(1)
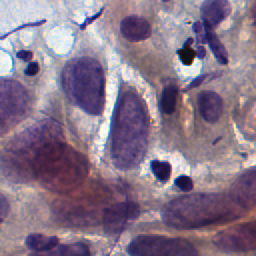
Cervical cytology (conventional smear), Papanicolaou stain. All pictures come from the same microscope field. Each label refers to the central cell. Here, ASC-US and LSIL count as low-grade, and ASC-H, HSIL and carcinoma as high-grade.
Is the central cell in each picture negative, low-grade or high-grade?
Seen here: high-grade (ASC-H or worse).
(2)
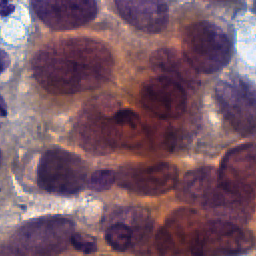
High-grade (ASC-H or worse).
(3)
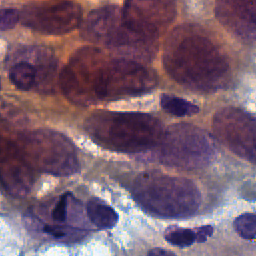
Classified as high-grade (ASC-H or worse).
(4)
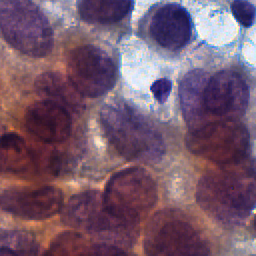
Read as high-grade (ASC-H or worse).